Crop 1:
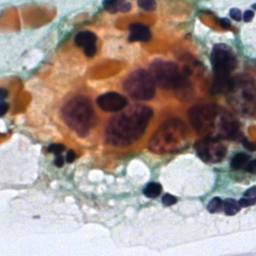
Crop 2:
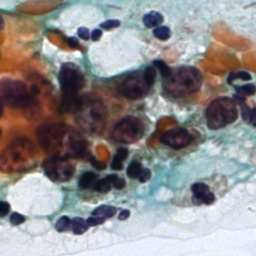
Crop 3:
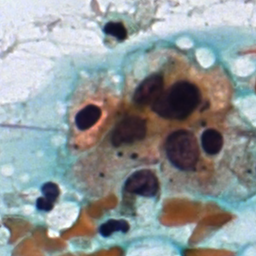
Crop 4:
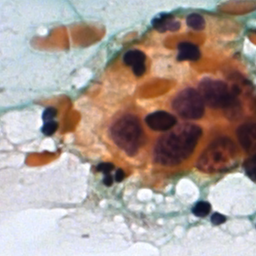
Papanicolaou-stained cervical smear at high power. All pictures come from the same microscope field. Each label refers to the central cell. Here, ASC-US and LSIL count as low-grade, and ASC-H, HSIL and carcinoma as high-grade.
Crop 1: high-grade
Crop 2: high-grade
Crop 3: high-grade
Crop 4: high-grade